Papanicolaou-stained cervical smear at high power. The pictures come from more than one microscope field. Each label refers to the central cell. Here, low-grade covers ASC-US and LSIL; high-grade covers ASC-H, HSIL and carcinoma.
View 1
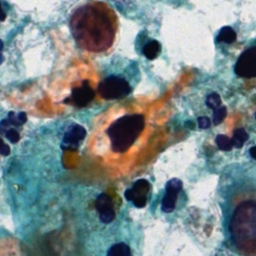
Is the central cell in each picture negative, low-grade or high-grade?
Read as low-grade.
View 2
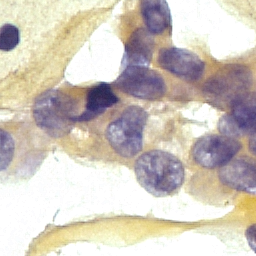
Seen here: negative for intraepithelial lesion or malignancy (NILM).
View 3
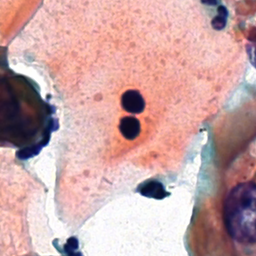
Seen here: negative for intraepithelial lesion or malignancy (NILM).
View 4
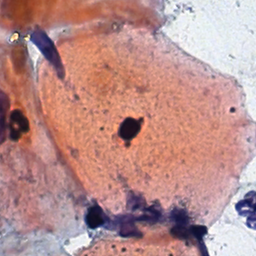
Negative for intraepithelial lesion or malignancy (NILM).
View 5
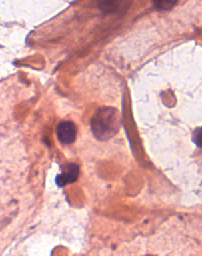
Read as negative for intraepithelial lesion or malignancy (NILM).
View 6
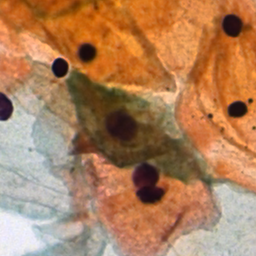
Interpretation: negative for intraepithelial lesion or malignancy (NILM).